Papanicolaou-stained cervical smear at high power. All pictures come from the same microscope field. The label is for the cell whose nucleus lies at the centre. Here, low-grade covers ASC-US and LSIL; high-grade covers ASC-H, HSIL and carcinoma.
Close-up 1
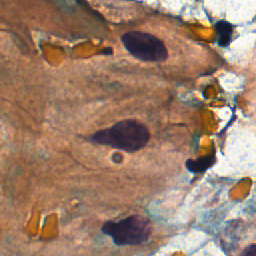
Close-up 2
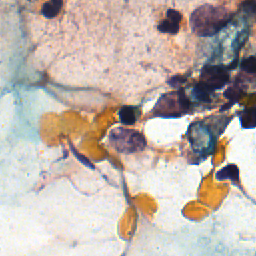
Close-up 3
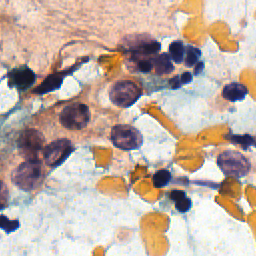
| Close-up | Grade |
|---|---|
| 1 | atypical or low-grade squamous change (ASC-US or LSIL) |
| 2 | negative for intraepithelial lesion or malignancy (NILM) |
| 3 | negative for intraepithelial lesion or malignancy (NILM) |